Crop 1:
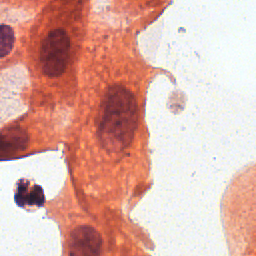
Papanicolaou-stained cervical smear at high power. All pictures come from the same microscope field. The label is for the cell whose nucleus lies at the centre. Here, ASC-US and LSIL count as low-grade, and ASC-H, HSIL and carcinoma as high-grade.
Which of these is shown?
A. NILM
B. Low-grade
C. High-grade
B. Low-grade
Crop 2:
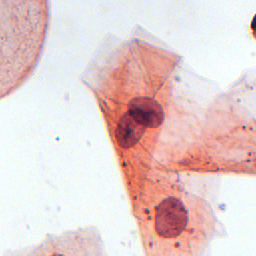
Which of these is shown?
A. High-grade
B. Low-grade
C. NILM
C. NILM
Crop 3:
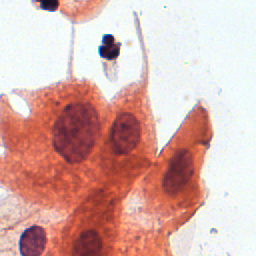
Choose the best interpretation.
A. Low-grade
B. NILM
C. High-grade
A. Low-grade